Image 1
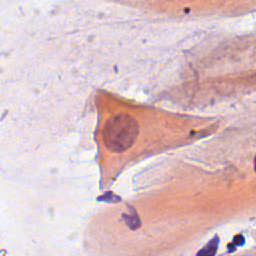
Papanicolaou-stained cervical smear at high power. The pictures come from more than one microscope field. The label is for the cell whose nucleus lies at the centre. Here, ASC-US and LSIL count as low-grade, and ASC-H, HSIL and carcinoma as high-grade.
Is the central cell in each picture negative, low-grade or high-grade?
Read as negative for intraepithelial lesion or malignancy (NILM).
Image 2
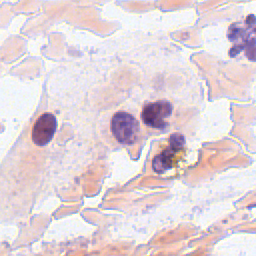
Read as negative for intraepithelial lesion or malignancy (NILM).
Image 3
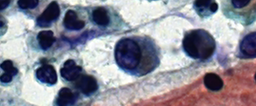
Seen here: high-grade (ASC-H or worse).
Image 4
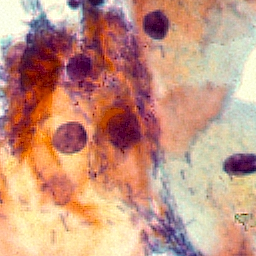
Read as negative for intraepithelial lesion or malignancy (NILM).